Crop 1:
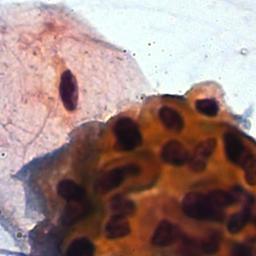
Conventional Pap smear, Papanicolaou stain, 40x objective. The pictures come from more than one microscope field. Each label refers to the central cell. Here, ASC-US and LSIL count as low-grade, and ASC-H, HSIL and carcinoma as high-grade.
Atypical or low-grade squamous change (ASC-US or LSIL).
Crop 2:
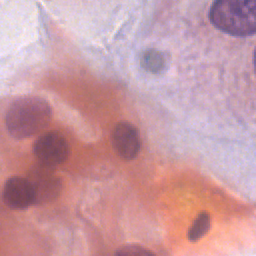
Negative for intraepithelial lesion or malignancy (NILM).
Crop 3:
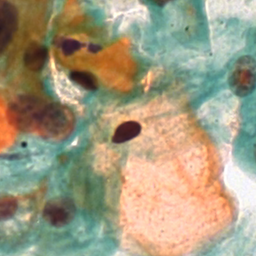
Interpretation: negative for intraepithelial lesion or malignancy (NILM).
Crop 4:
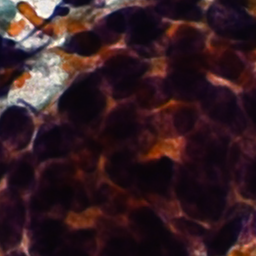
High-grade.
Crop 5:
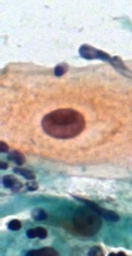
Negative for intraepithelial lesion or malignancy (NILM).
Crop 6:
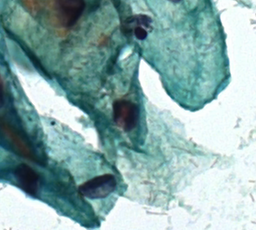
Negative for intraepithelial lesion or malignancy (NILM).